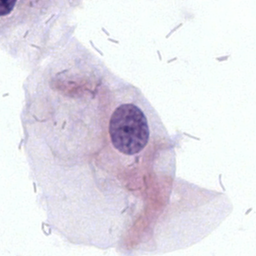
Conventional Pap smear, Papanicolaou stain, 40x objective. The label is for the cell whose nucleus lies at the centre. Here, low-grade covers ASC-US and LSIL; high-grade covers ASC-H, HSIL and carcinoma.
Interpretation: negative for intraepithelial lesion or malignancy (NILM).